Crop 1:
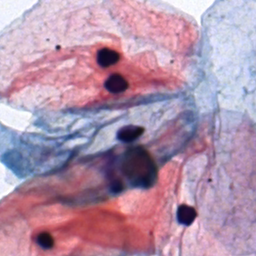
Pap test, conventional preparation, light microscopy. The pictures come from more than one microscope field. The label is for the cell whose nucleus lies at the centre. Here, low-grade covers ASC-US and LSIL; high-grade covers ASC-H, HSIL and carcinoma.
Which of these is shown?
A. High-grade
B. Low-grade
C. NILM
C. NILM
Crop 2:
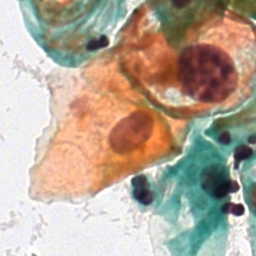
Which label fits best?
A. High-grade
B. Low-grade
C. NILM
C. NILM